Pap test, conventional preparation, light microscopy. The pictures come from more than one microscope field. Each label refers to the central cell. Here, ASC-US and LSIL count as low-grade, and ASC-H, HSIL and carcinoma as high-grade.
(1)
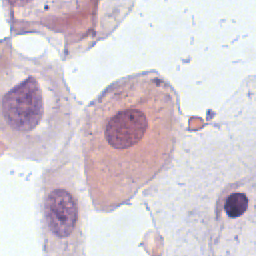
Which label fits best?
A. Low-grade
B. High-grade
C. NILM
A. Low-grade
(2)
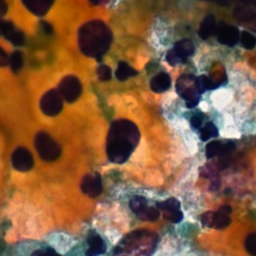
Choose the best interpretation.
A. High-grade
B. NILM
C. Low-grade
C. Low-grade